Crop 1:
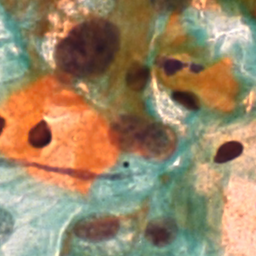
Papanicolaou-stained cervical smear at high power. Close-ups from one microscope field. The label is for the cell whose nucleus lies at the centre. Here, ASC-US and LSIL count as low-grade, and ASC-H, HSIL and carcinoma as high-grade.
Negative for intraepithelial lesion or malignancy (NILM).
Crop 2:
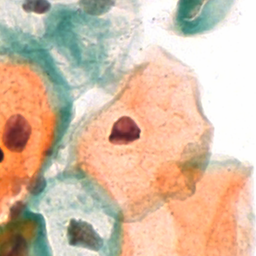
Seen here: negative for intraepithelial lesion or malignancy (NILM).
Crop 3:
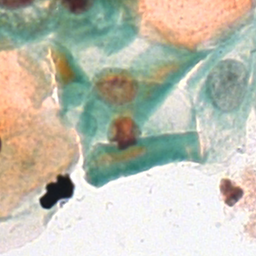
Classified as negative for intraepithelial lesion or malignancy (NILM).
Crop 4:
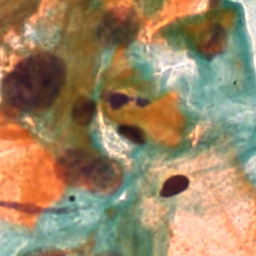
Classified as negative for intraepithelial lesion or malignancy (NILM).
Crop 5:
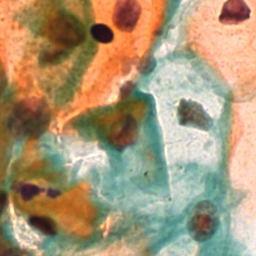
Interpretation: negative for intraepithelial lesion or malignancy (NILM).